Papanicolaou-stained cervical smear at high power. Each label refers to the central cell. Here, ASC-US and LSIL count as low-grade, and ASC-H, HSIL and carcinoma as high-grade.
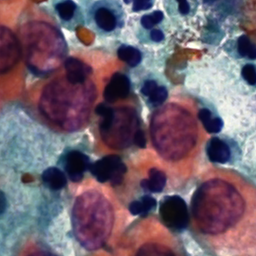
{"grade": "high-grade"}